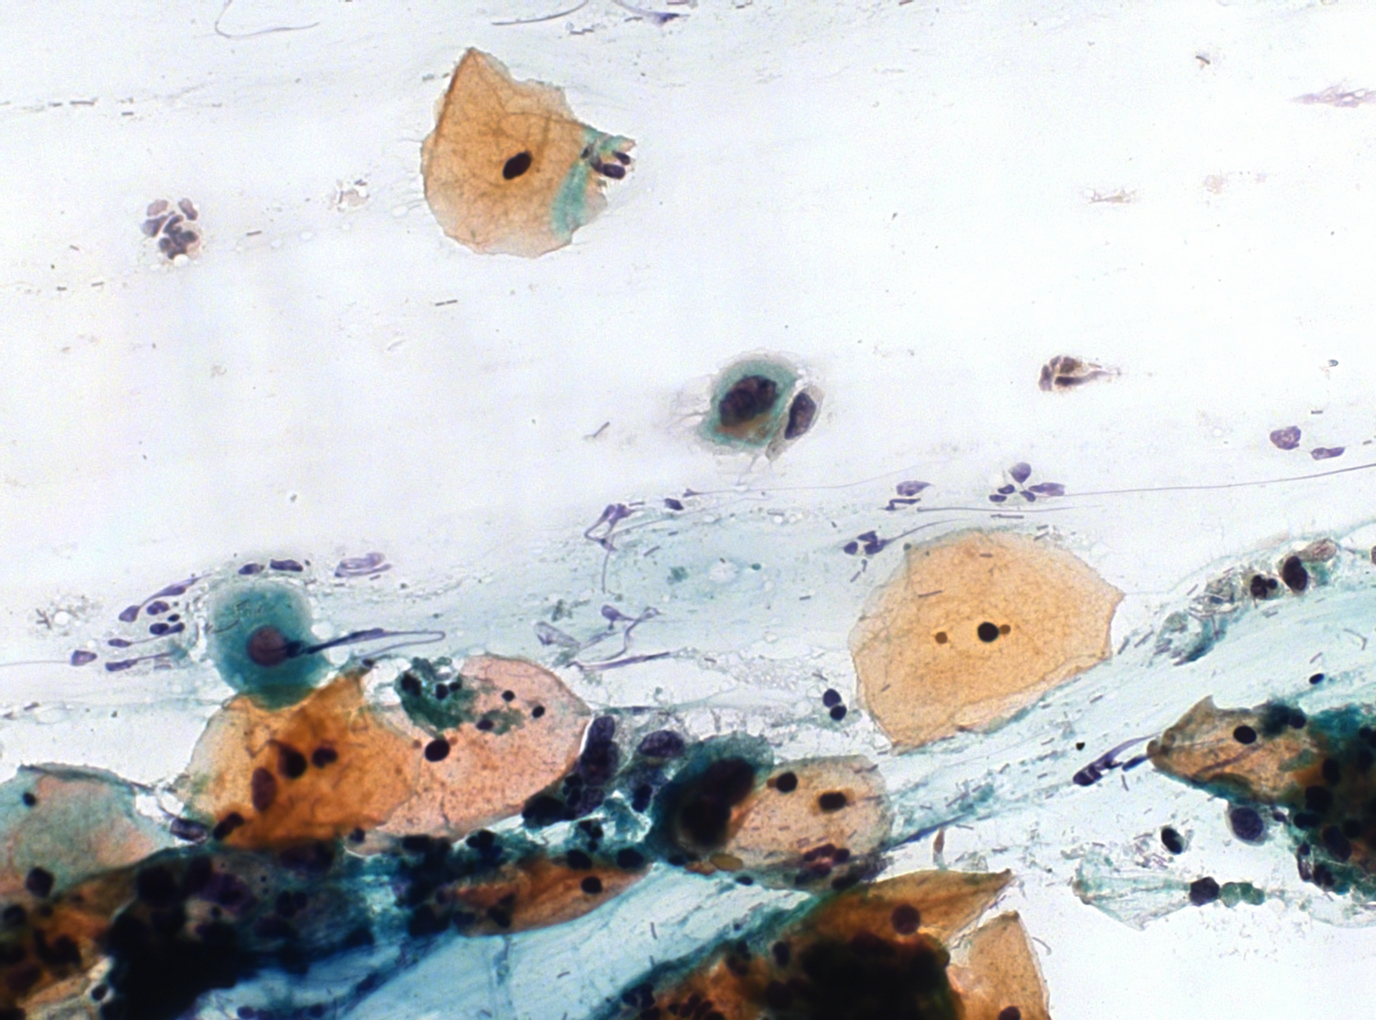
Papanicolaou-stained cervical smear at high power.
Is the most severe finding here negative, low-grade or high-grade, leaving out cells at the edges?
High-grade (ASC-H or worse).
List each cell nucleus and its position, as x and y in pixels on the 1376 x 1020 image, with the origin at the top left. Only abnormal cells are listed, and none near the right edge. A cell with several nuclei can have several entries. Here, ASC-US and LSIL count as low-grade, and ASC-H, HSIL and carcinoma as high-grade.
High-grade squamous abnormality (ASC-H, HSIL or carcinoma): x=755, y=394; x=735, y=400; x=802, y=413; x=730, y=779; x=699, y=820